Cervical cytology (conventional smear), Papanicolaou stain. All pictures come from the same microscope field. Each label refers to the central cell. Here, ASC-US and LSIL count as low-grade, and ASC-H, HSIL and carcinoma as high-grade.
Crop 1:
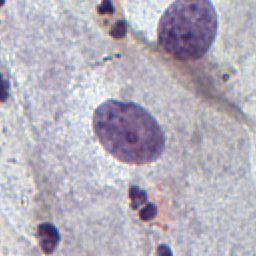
Interpretation: low-grade.
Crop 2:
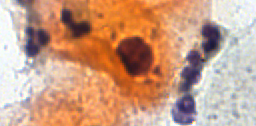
Interpretation: low-grade.
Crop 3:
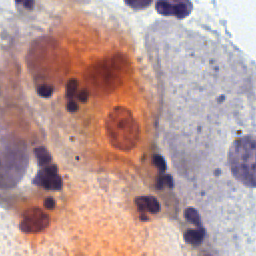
Seen here: negative (NILM).
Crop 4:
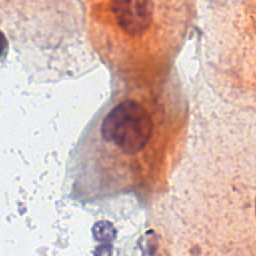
Classified as low-grade.
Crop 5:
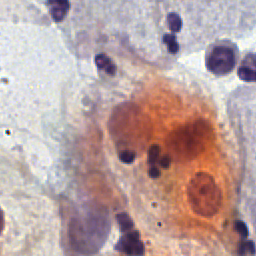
Negative (NILM).